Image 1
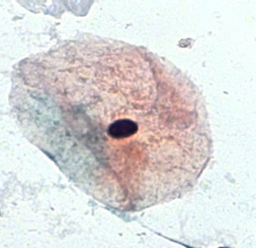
Pap test, conventional preparation, light microscopy.
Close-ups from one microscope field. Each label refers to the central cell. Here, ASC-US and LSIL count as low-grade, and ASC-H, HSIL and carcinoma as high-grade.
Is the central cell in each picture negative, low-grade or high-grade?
NILM.
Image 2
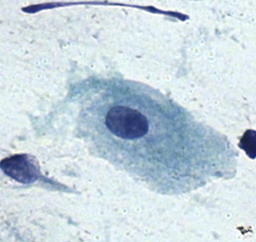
Read as NILM.
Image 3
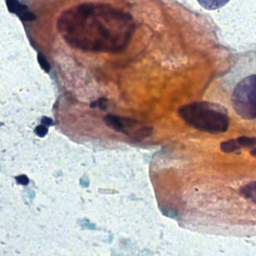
Seen here: low-grade (ASC-US or LSIL).